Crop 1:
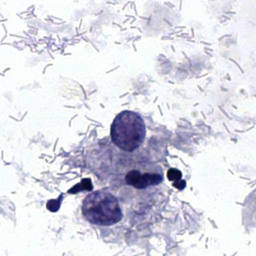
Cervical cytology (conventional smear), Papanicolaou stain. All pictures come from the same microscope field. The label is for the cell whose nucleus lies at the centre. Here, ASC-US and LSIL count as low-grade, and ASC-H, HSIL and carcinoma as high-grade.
Grade: negative (NILM)
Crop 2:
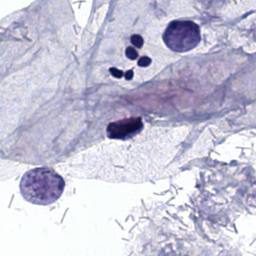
Grade: negative (NILM)
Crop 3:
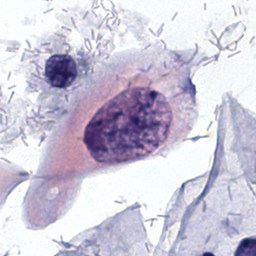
Grade: low-grade range, ASC-US to LSIL
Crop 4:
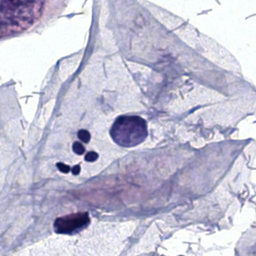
Grade: negative (NILM)